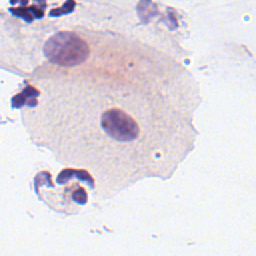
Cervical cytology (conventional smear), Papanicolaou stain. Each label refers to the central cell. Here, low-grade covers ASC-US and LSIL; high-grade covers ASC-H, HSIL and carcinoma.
Classified as negative (NILM).